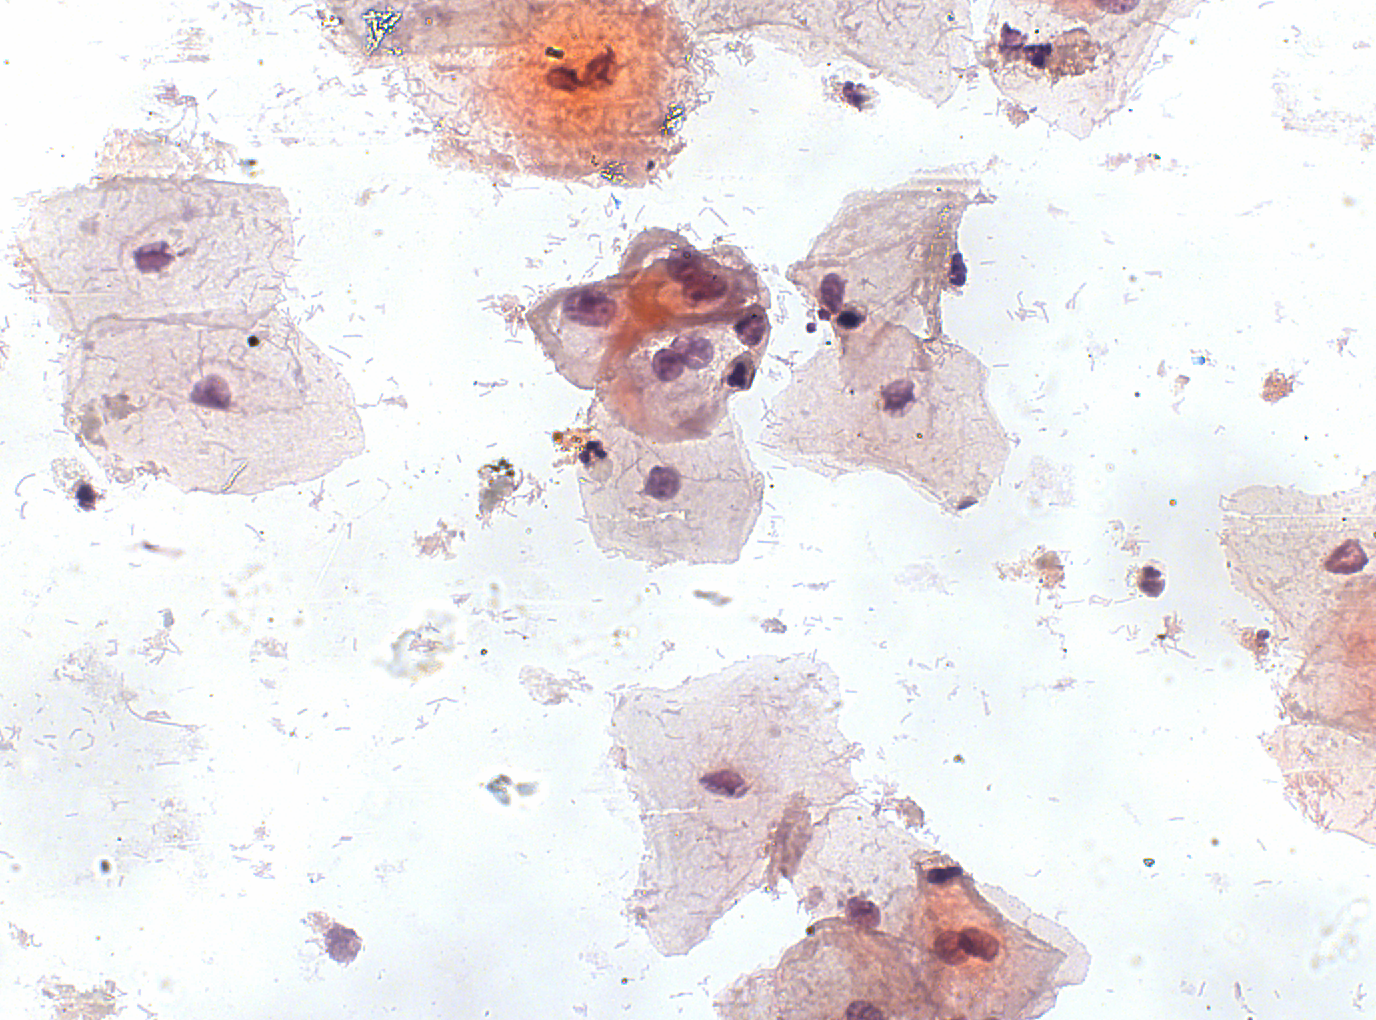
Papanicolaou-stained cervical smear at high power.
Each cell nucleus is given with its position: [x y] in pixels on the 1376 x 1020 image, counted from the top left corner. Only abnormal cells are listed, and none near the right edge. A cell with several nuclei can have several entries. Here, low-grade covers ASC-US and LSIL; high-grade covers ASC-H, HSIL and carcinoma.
Low-grade range, ASC-US to LSIL: [683 258]; [708 288]; [597 305]; [697 349]; [669 363]
Highest grade among these cells: low-grade range, ASC-US to LSIL.